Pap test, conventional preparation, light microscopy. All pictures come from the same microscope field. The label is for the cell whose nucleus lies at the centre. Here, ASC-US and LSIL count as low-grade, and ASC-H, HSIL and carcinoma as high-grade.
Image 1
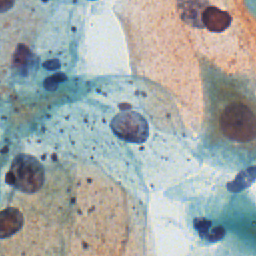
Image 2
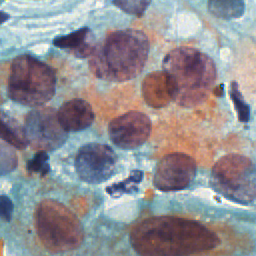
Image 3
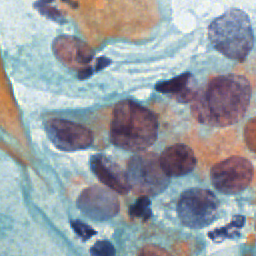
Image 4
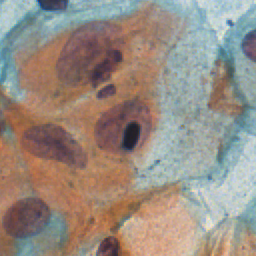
Image 1: negative (NILM)
Image 2: high-grade (ASC-H or worse)
Image 3: high-grade (ASC-H or worse)
Image 4: low-grade